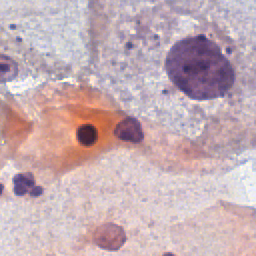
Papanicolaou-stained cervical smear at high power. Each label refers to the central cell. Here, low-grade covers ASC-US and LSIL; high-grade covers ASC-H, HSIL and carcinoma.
Interpretation: negative for intraepithelial lesion or malignancy (NILM).